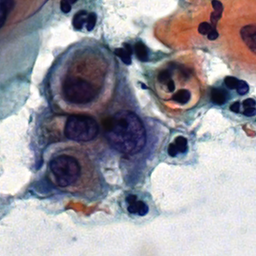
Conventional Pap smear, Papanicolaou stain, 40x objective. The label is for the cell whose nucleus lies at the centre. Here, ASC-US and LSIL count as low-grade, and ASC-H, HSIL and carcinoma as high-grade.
Seen here: high-grade.